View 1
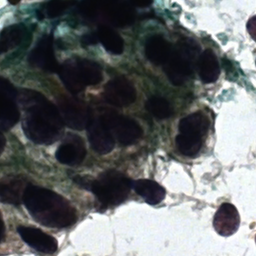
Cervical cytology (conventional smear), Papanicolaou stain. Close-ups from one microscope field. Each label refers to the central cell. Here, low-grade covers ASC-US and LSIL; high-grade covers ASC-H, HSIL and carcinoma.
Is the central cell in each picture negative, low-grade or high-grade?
Interpretation: high-grade.
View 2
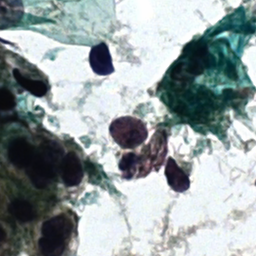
Interpretation: high-grade.
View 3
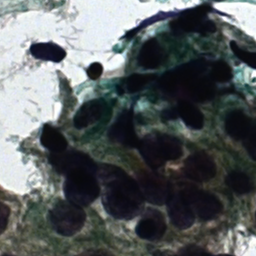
Read as high-grade.
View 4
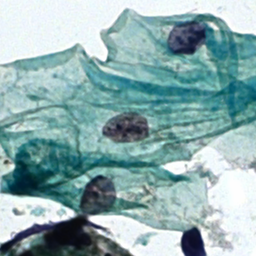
Read as NILM.
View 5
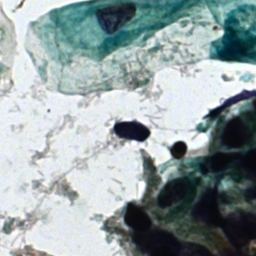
Interpretation: high-grade.
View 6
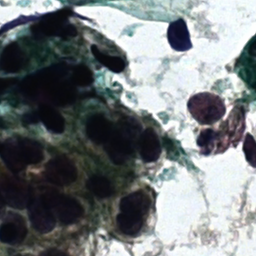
Classified as high-grade.
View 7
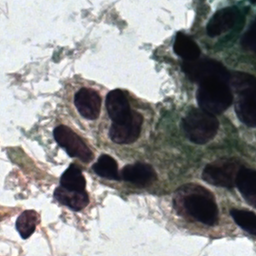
Read as high-grade.
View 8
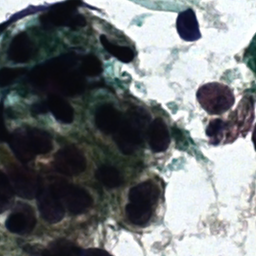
Classified as high-grade.